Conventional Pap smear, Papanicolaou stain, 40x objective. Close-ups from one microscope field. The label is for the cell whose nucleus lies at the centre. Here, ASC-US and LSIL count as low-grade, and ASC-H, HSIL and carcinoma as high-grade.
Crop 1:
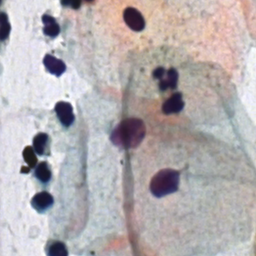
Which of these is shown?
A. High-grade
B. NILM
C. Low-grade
B. NILM
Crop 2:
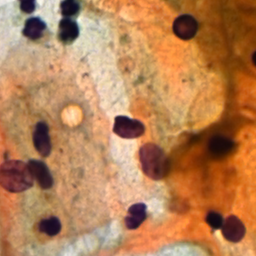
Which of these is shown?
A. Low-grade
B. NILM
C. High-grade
B. NILM
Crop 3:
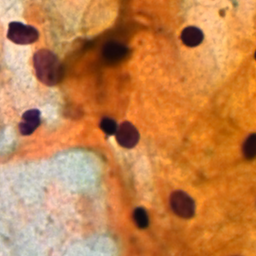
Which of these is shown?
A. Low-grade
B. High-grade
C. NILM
C. NILM